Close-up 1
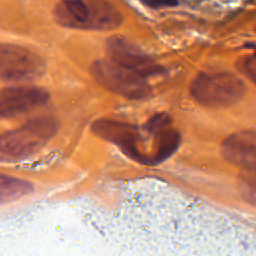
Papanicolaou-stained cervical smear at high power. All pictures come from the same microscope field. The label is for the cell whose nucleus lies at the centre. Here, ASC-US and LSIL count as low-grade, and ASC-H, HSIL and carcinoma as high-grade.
Seen here: low-grade.
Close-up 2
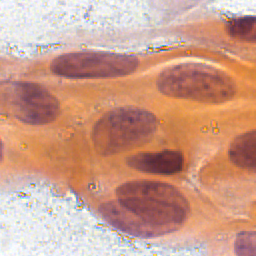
Read as low-grade.
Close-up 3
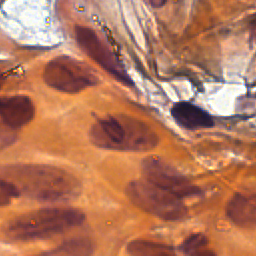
Read as low-grade.
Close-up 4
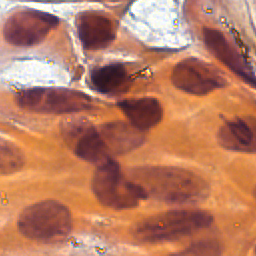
Interpretation: low-grade.
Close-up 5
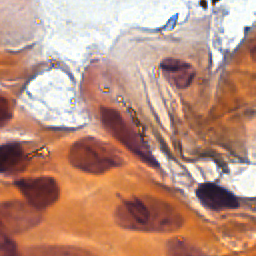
Read as low-grade.
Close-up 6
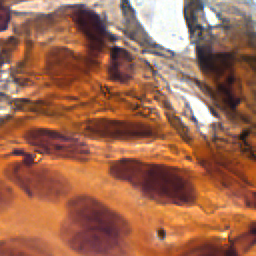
Seen here: low-grade.
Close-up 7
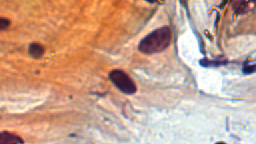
Classified as NILM.
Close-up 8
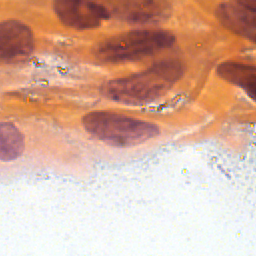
Seen here: low-grade.